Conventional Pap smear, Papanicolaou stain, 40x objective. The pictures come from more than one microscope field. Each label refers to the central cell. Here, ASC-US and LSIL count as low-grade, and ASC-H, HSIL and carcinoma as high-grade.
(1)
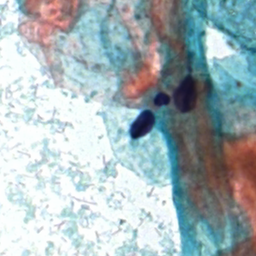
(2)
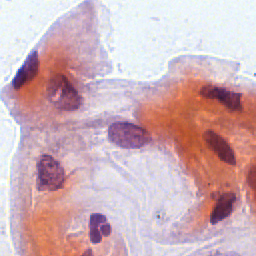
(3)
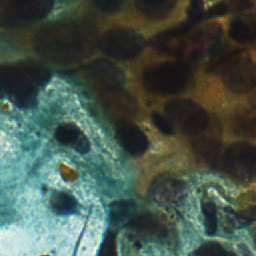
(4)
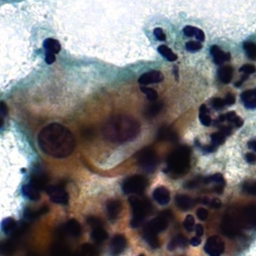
Image 1: negative (NILM)
Image 2: low-grade
Image 3: high-grade (ASC-H or worse)
Image 4: low-grade